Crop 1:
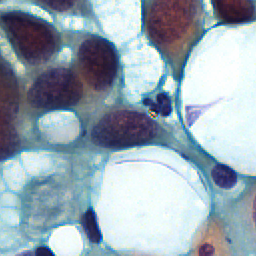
Cervical cytology (conventional smear), Papanicolaou stain.
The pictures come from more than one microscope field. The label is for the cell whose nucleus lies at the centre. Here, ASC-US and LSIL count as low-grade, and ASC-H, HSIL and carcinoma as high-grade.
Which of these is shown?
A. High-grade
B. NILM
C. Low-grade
A. High-grade
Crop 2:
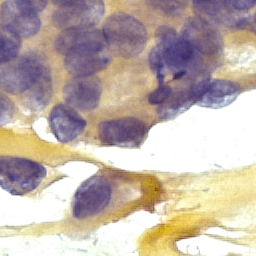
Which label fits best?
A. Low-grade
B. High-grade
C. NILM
C. NILM
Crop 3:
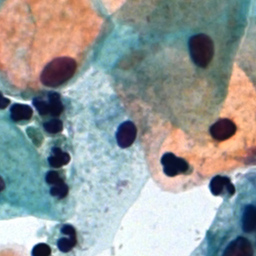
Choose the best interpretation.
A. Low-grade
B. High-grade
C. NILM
C. NILM